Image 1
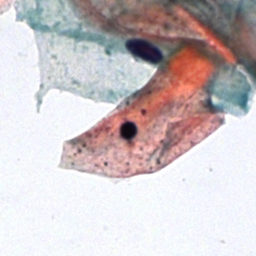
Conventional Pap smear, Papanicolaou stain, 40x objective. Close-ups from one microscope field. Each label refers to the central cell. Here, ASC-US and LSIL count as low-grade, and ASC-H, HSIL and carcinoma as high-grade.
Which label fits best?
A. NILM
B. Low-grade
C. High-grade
A. NILM
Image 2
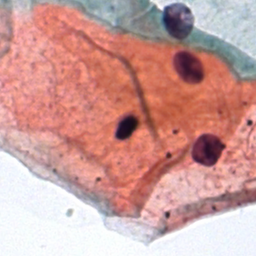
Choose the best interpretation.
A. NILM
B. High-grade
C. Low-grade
A. NILM
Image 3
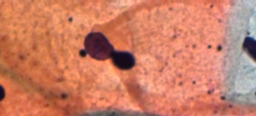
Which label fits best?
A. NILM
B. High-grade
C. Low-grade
A. NILM